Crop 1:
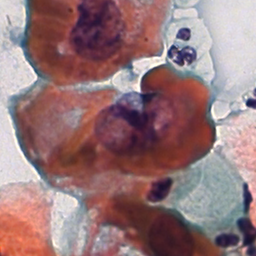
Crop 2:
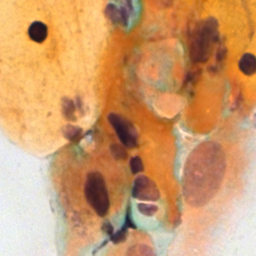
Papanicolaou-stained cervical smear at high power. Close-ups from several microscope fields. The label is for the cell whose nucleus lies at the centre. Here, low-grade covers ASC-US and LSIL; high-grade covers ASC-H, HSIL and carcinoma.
Crop 1: atypical or low-grade squamous change (ASC-US or LSIL)
Crop 2: atypical or low-grade squamous change (ASC-US or LSIL)